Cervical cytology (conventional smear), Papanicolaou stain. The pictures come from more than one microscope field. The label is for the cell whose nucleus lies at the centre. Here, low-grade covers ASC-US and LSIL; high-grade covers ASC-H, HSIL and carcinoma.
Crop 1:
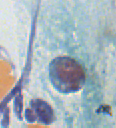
Read as negative for intraepithelial lesion or malignancy (NILM).
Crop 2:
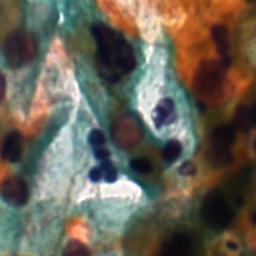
Negative for intraepithelial lesion or malignancy (NILM).
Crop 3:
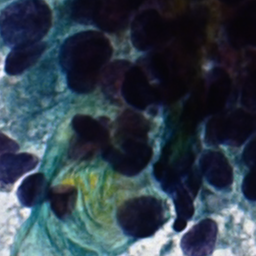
High-grade.